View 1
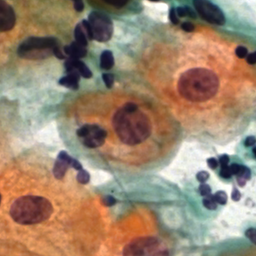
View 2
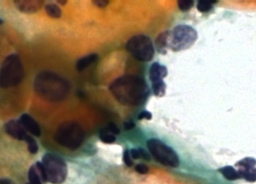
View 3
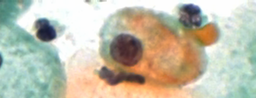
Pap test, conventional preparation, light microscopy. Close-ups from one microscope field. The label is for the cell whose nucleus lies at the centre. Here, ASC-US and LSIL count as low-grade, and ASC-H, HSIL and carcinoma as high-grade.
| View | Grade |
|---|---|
| 1 | negative for intraepithelial lesion or malignancy (NILM) |
| 2 | negative for intraepithelial lesion or malignancy (NILM) |
| 3 | negative for intraepithelial lesion or malignancy (NILM) |